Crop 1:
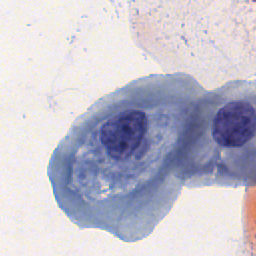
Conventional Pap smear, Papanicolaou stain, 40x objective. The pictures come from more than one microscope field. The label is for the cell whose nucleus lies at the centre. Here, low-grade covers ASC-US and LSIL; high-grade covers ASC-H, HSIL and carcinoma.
{"grade": "low-grade"}
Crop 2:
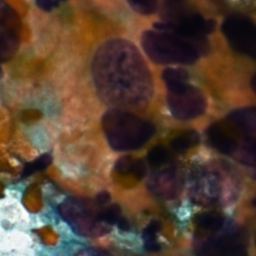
{"grade": "high-grade"}
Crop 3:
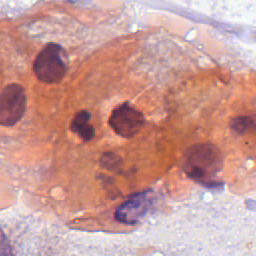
{"grade": "NILM"}
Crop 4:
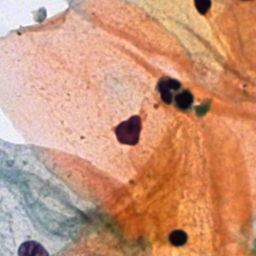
{"grade": "NILM"}
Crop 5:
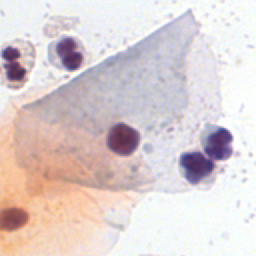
{"grade": "NILM"}
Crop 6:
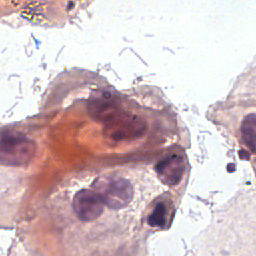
{"grade": "low-grade"}